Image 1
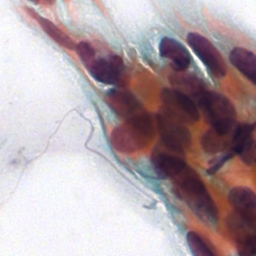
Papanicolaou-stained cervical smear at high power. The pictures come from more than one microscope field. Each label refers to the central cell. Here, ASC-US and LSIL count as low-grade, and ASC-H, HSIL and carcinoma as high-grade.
Interpretation: high-grade range, ASC-H to squamous cell carcinoma.
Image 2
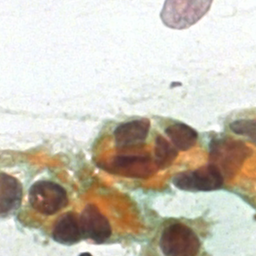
Interpretation: high-grade range, ASC-H to squamous cell carcinoma.
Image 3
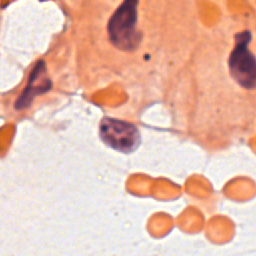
Seen here: NILM.
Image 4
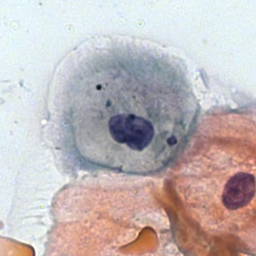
Classified as low-grade (ASC-US or LSIL).
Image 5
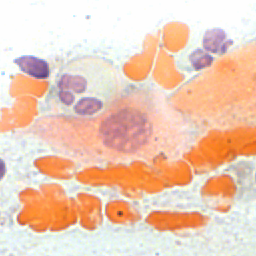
Read as NILM.